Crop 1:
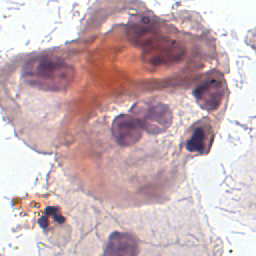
Conventional Pap smear, Papanicolaou stain, 40x objective.
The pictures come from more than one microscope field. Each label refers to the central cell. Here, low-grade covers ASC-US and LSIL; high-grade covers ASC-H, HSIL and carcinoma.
Low-grade range, ASC-US to LSIL.
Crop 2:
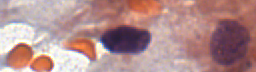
Negative (NILM).